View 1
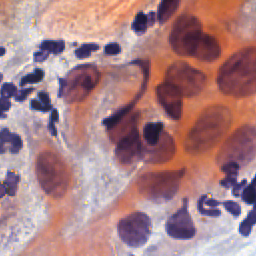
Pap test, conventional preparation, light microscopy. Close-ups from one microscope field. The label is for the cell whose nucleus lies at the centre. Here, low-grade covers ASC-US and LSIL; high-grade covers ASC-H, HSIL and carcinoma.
Grade: negative for intraepithelial lesion or malignancy (NILM)
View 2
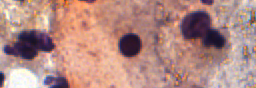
Grade: negative for intraepithelial lesion or malignancy (NILM)
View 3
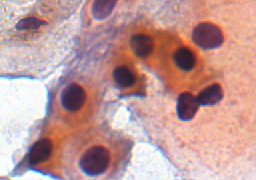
Grade: negative for intraepithelial lesion or malignancy (NILM)